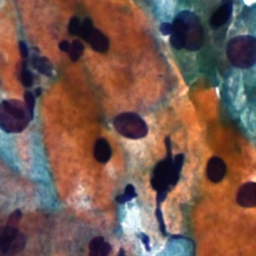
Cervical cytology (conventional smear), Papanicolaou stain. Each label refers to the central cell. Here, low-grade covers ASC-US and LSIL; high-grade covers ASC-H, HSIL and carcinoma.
Interpretation: negative (NILM).